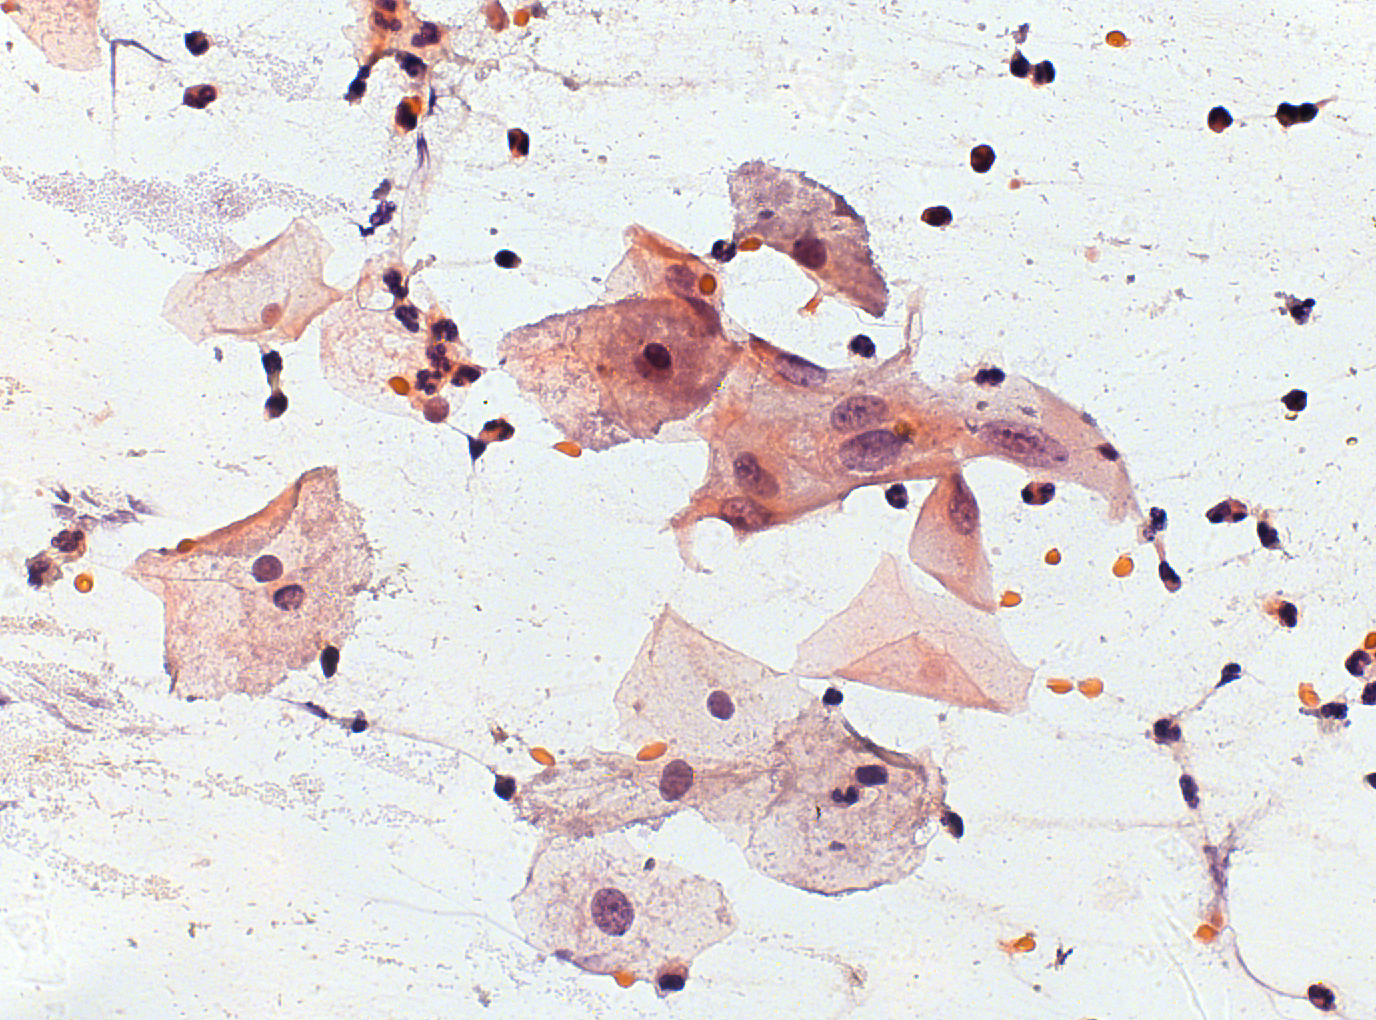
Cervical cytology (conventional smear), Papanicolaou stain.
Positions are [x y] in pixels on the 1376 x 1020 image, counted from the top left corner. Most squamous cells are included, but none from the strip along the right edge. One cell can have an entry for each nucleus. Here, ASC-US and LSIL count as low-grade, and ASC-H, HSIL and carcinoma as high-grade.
Atypical or low-grade squamous change (ASC-US or LSIL): [801 366]; [851 410]; [1024 444]; [863 447]; [752 473]; [967 511]; [743 513]
NILM: [807 250]; [662 352]; [276 554]; [291 593]; [727 698]; [870 772]; [683 777]; [618 909]
Listed nuclei by grade: 8 NILM and 7 low-grade.
Most severe finding listed: low-grade (ASC-US or LSIL).